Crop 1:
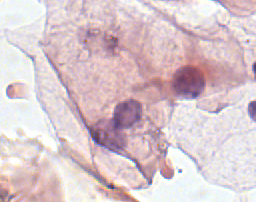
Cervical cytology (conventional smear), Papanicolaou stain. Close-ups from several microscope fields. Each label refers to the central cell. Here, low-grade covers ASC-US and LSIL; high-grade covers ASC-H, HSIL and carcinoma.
Grade: negative (NILM)
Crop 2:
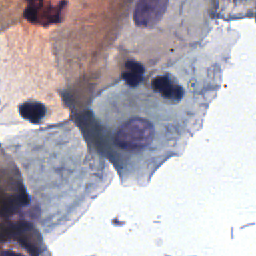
Grade: negative (NILM)
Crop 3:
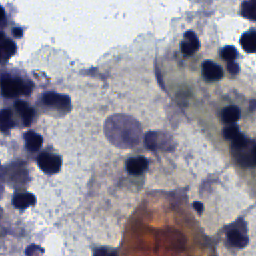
Grade: negative (NILM)
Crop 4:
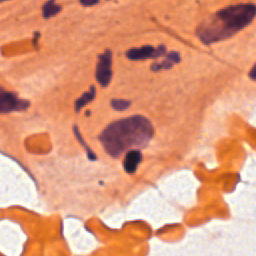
Grade: low-grade range, ASC-US to LSIL
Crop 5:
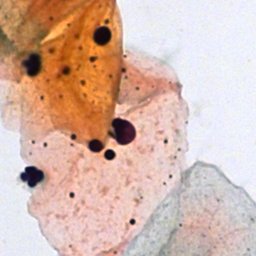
Grade: negative (NILM)
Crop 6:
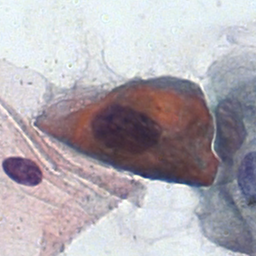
Grade: low-grade range, ASC-US to LSIL
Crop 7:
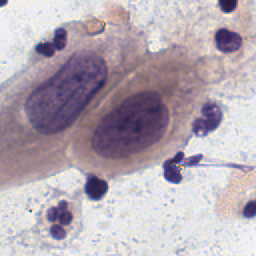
Grade: low-grade range, ASC-US to LSIL
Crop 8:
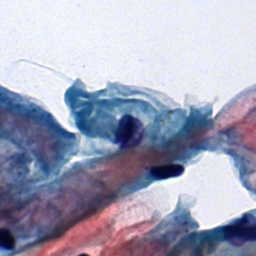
Grade: negative (NILM)